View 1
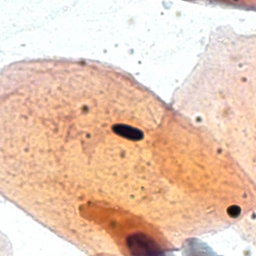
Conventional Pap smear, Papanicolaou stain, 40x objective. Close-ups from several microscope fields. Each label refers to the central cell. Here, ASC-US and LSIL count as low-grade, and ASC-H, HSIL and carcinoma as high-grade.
Read as negative (NILM).
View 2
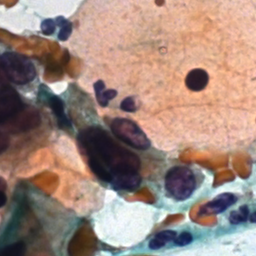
Read as high-grade.